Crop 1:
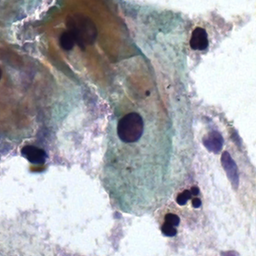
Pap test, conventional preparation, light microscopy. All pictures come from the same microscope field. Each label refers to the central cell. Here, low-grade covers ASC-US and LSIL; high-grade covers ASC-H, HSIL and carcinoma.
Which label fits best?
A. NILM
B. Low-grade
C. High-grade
A. NILM
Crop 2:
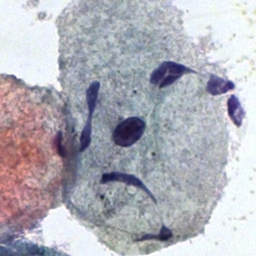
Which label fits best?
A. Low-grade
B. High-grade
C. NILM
C. NILM